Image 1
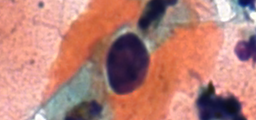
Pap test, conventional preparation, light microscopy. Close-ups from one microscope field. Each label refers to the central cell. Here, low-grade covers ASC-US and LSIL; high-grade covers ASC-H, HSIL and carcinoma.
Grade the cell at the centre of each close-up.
Interpretation: low-grade (ASC-US or LSIL).
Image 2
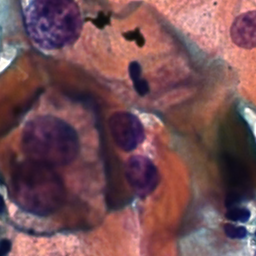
Interpretation: low-grade (ASC-US or LSIL).
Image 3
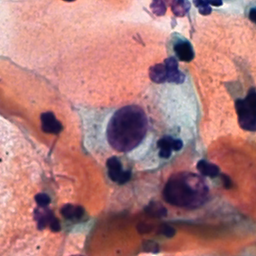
Low-grade (ASC-US or LSIL).
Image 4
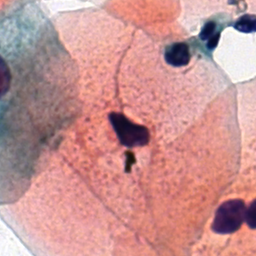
Negative for intraepithelial lesion or malignancy (NILM).
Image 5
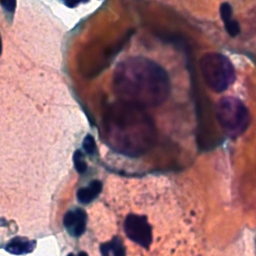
Seen here: low-grade (ASC-US or LSIL).
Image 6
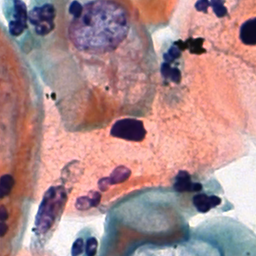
Negative for intraepithelial lesion or malignancy (NILM).
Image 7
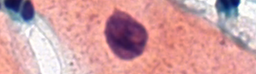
Interpretation: low-grade (ASC-US or LSIL).
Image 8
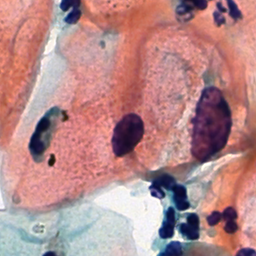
Negative for intraepithelial lesion or malignancy (NILM).